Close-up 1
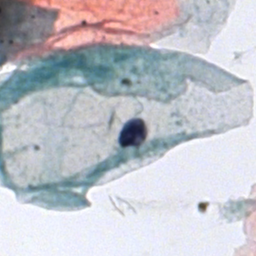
Pap test, conventional preparation, light microscopy.
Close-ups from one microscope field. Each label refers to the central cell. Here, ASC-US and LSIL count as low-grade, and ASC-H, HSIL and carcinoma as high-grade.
Classified as negative for intraepithelial lesion or malignancy (NILM).
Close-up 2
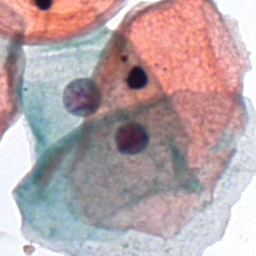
Read as negative for intraepithelial lesion or malignancy (NILM).
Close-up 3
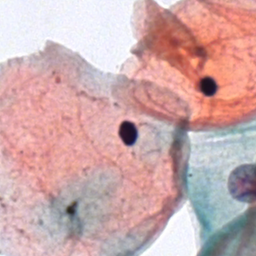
Read as negative for intraepithelial lesion or malignancy (NILM).
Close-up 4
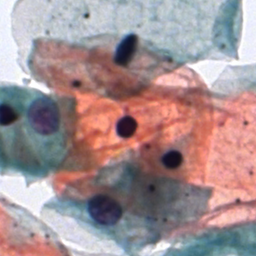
Negative for intraepithelial lesion or malignancy (NILM).
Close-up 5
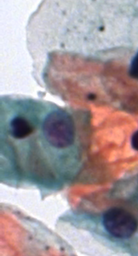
Interpretation: negative for intraepithelial lesion or malignancy (NILM).